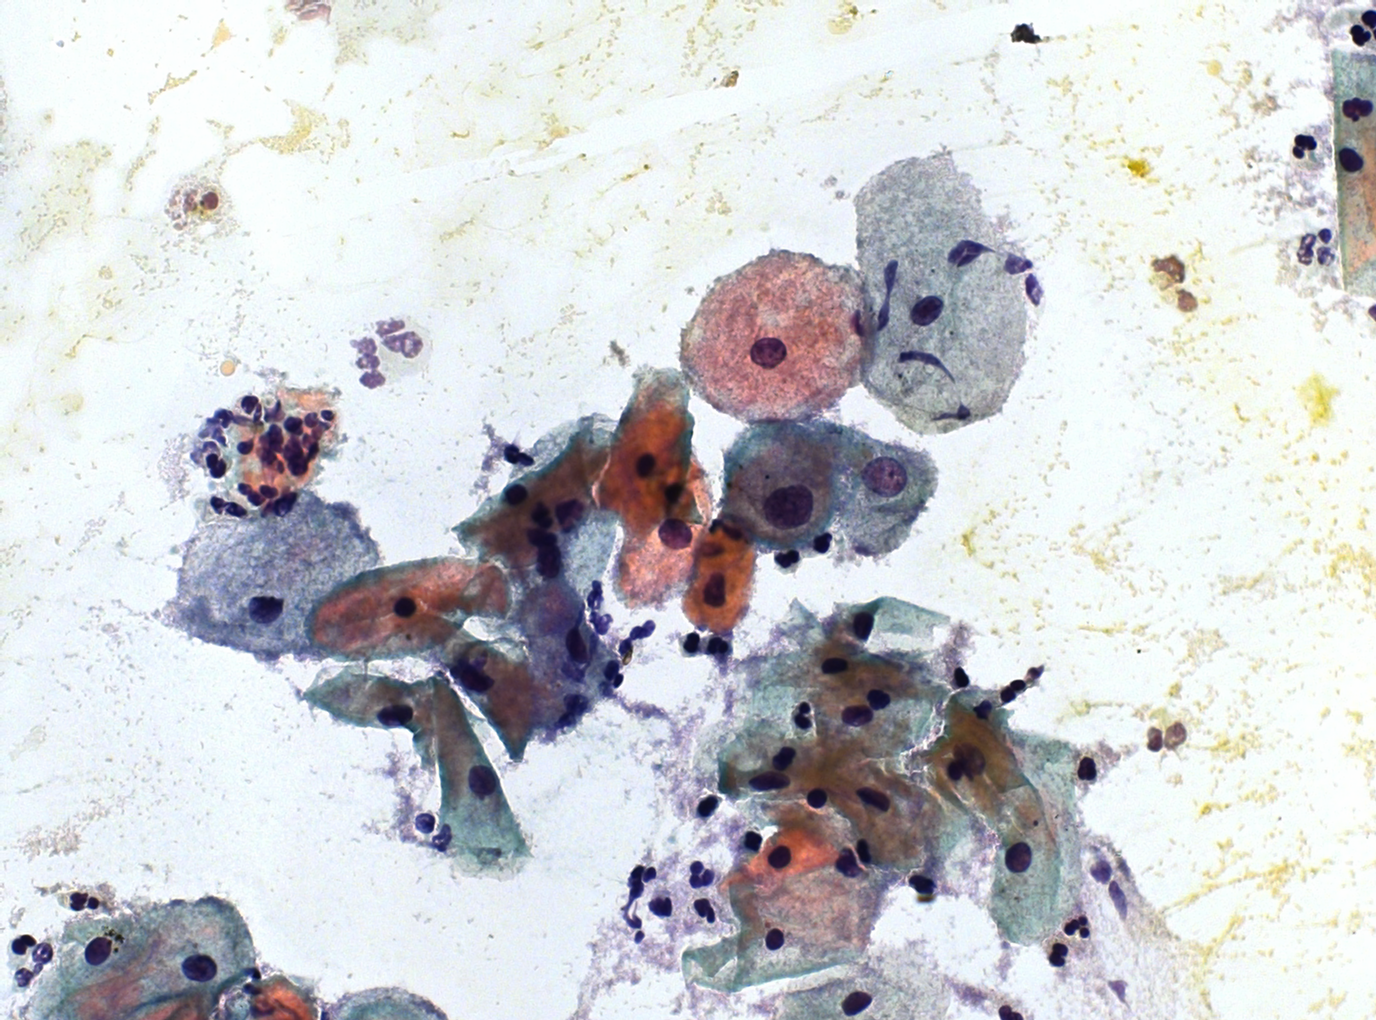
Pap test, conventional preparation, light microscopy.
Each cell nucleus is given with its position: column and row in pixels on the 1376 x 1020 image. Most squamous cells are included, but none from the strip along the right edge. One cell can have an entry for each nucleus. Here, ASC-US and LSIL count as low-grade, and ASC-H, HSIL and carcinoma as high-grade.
NILM at column 926, row 307
NILM at column 770, row 348
NILM at column 647, row 462
Low-grade at column 887, row 473
NILM at column 511, row 498
Low-grade at column 791, row 505
NILM at column 683, row 534
NILM at column 551, row 560
NILM at column 718, row 584
NILM at column 410, row 604
NILM at column 263, row 607
NILM at column 863, row 625
NILM at column 576, row 644
NILM at column 836, row 671
NILM at column 480, row 675
NILM at column 400, row 711
NILM at column 856, row 716
NILM at column 972, row 758
NILM at column 780, row 774
NILM at column 470, row 784
NILM at column 816, row 798
NILM at column 878, row 798
NILM at column 1016, row 858
NILM at column 782, row 860
NILM at column 771, row 942
NILM at column 100, row 950
NILM at column 202, row 966
NILM at column 855, row 999
Listed nuclei by grade: 26 NILM and 2 low-grade.
Highest grade among these cells: atypical or low-grade squamous change (ASC-US or LSIL).